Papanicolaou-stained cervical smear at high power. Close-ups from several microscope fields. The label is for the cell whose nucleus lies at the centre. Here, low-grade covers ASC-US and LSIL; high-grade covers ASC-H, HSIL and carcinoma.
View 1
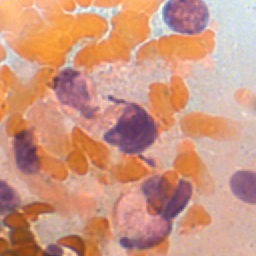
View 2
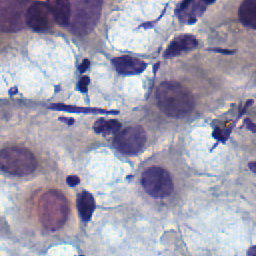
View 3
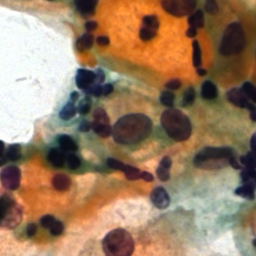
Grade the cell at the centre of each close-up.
View 1: NILM
View 2: NILM
View 3: NILM